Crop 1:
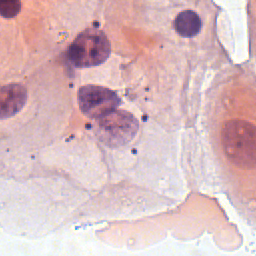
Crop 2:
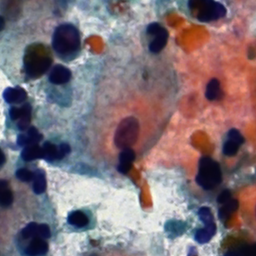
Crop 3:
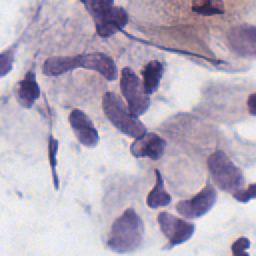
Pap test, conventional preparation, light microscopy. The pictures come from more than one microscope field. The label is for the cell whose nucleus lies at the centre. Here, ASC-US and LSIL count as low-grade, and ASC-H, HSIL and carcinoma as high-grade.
Crop 1: atypical or low-grade squamous change (ASC-US or LSIL)
Crop 2: NILM
Crop 3: NILM